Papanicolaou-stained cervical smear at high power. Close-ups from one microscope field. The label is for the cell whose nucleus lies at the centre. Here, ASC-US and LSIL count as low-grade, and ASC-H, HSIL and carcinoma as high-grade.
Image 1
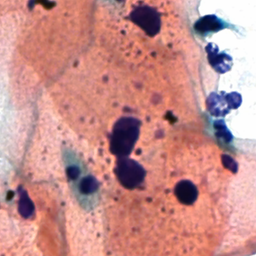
{"grade": "NILM"}
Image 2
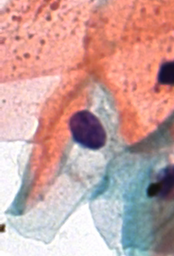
{"grade": "NILM"}
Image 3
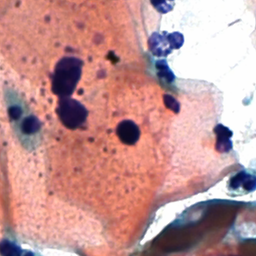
{"grade": "NILM"}